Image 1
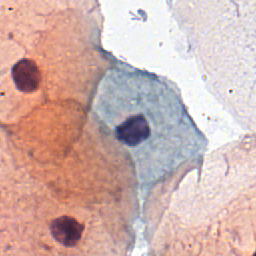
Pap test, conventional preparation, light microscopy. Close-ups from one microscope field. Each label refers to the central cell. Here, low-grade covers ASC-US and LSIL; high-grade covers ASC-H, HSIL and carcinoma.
{"grade": "NILM"}
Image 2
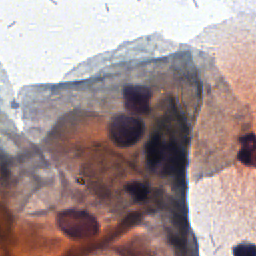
{"grade": "low-grade"}